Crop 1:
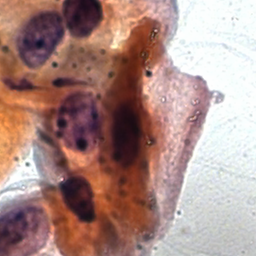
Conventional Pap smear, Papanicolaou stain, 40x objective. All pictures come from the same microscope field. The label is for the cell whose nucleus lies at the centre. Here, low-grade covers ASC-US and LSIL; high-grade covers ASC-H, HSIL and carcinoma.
Read as low-grade range, ASC-US to LSIL.
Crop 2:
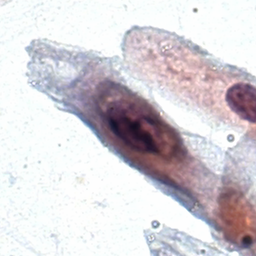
Low-grade range, ASC-US to LSIL.
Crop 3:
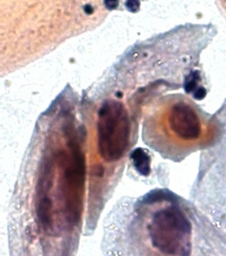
Read as low-grade range, ASC-US to LSIL.
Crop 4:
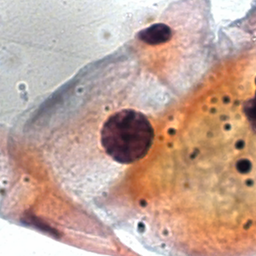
Interpretation: low-grade range, ASC-US to LSIL.
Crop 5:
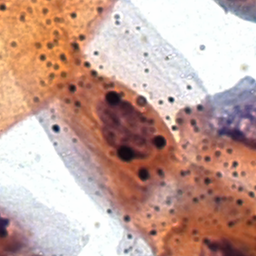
Seen here: low-grade range, ASC-US to LSIL.